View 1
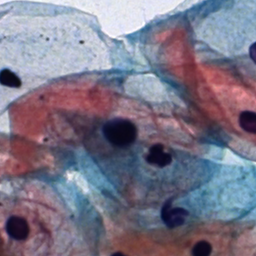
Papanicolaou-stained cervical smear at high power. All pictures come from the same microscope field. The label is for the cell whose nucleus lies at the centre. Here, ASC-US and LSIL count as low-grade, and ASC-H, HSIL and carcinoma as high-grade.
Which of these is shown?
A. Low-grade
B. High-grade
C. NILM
C. NILM
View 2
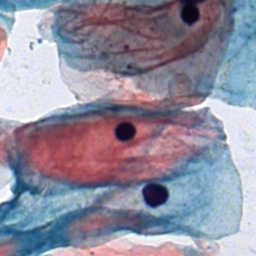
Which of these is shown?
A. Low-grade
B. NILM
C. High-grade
B. NILM
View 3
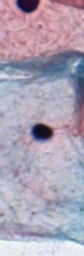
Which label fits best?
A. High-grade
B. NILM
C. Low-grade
B. NILM